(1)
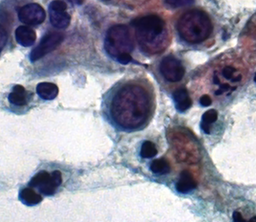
Cervical cytology (conventional smear), Papanicolaou stain.
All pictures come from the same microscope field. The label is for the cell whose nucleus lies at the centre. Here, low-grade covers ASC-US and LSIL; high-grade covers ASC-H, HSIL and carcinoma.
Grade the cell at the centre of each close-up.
Classified as high-grade range, ASC-H to squamous cell carcinoma.
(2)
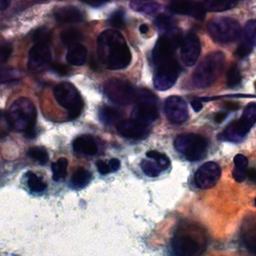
Classified as high-grade range, ASC-H to squamous cell carcinoma.